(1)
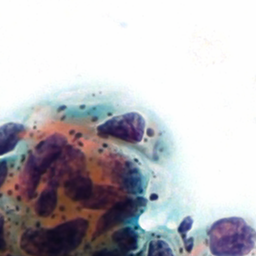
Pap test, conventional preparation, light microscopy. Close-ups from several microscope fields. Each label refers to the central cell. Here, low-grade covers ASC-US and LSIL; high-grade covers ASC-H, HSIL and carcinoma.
Interpretation: high-grade (ASC-H or worse).
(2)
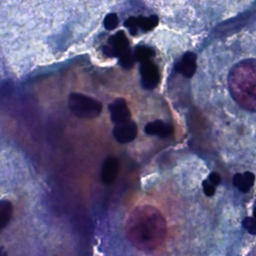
Interpretation: NILM.
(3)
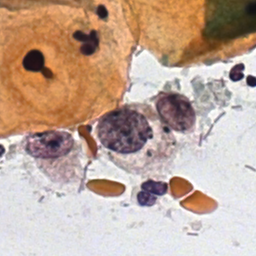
Seen here: high-grade (ASC-H or worse).
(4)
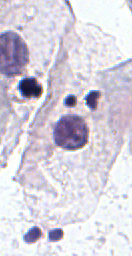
Seen here: NILM.
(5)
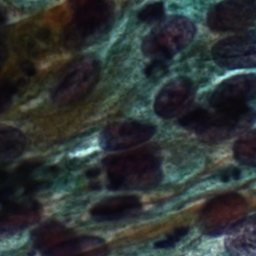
High-grade (ASC-H or worse).
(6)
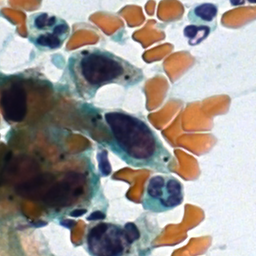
Read as high-grade (ASC-H or worse).
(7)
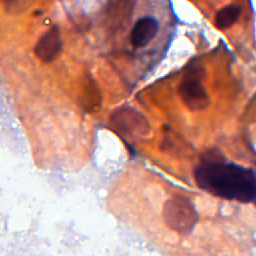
Classified as NILM.
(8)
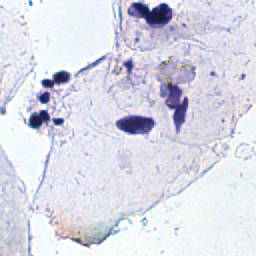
Interpretation: NILM.